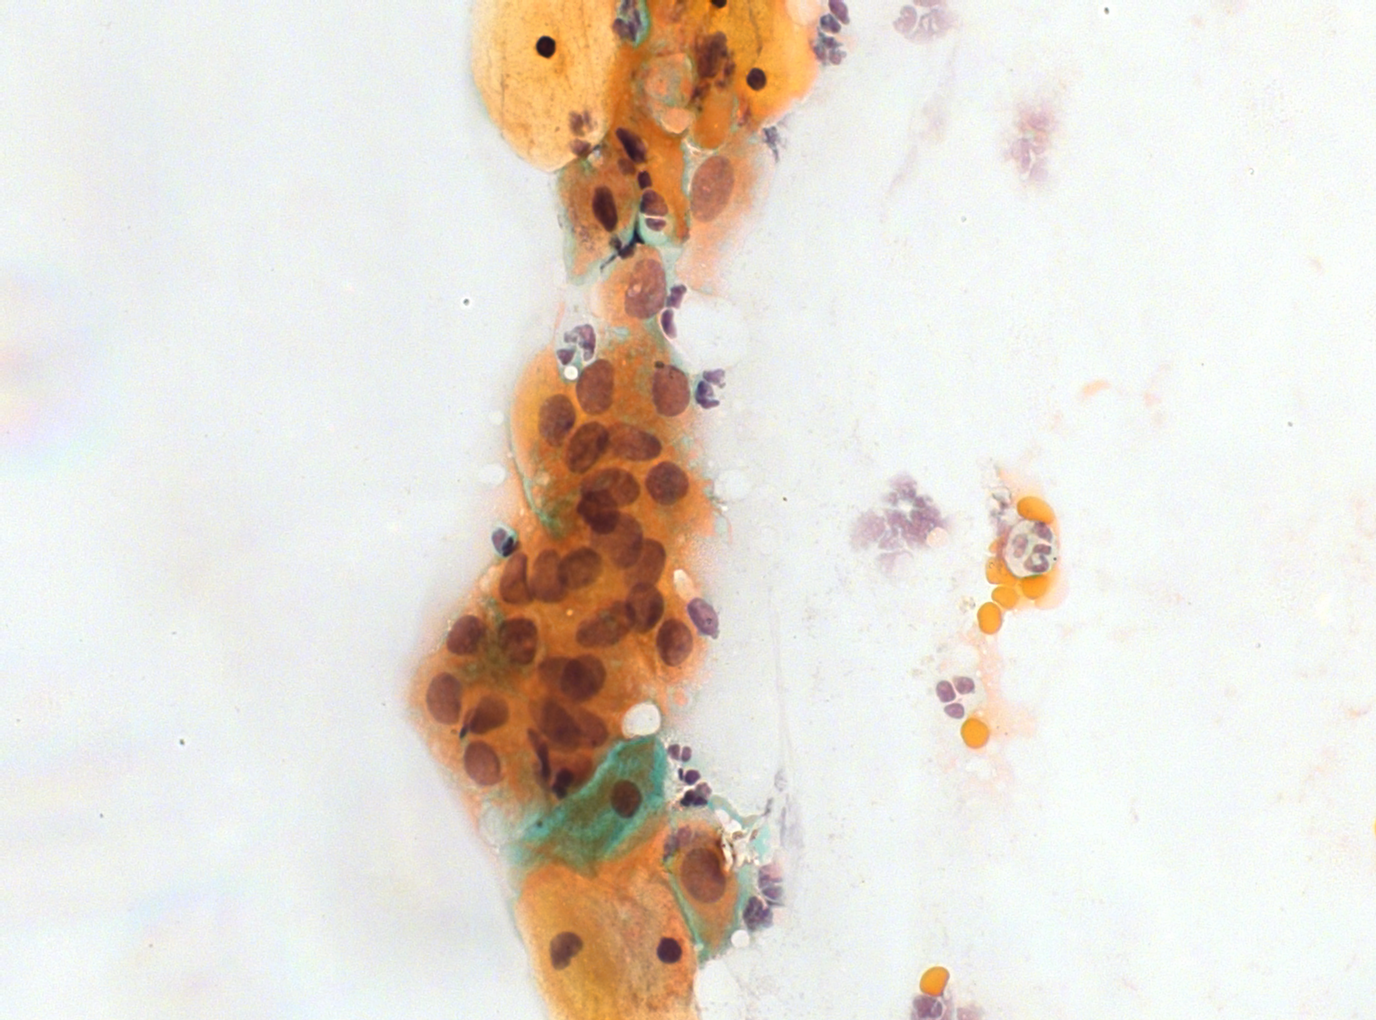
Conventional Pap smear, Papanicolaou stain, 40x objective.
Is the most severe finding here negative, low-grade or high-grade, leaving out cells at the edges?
High-grade range, ASC-H to squamous cell carcinoma.
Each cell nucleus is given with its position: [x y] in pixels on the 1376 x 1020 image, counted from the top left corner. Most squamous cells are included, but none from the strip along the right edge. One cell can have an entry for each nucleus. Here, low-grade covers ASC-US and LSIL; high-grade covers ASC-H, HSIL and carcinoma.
High-grade squamous abnormality (ASC-H, HSIL or carcinoma): [712 189]; [639 289]; [590 390]; [673 390]; [557 411]; [628 435]; [598 440]; [622 480]; [675 487]; [602 510]; [642 556]; [589 565]; [549 575]; [519 581]; [643 601]; [609 624]; [467 626]; [522 639]; [672 647]; [582 675]; [444 696]; [488 711]; [558 716]; [485 760]; [709 874]
Low-grade: [636 143]; [609 206]
Negative for intraepithelial lesion or malignancy (NILM): [549 45]; [755 75]; [624 796]; [560 946]; [674 947]
Listed nuclei by grade: 25 high-grade, 5 NILM and 2 low-grade.